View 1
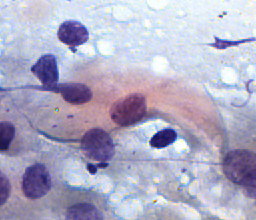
Pap test, conventional preparation, light microscopy.
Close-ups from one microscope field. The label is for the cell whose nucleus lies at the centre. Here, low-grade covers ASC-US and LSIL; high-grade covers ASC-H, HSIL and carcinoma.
Negative for intraepithelial lesion or malignancy (NILM).
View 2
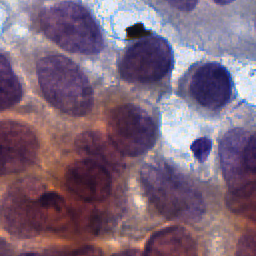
High-grade (ASC-H or worse).
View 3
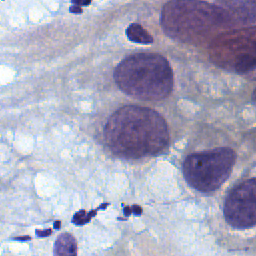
High-grade (ASC-H or worse).
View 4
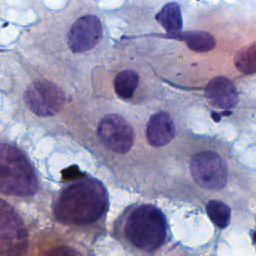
Interpretation: negative for intraepithelial lesion or malignancy (NILM).
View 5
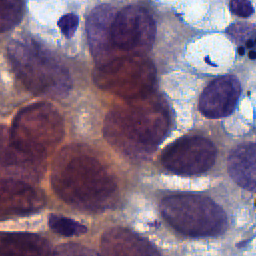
High-grade (ASC-H or worse).
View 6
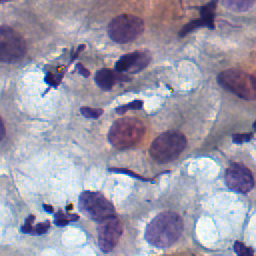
Seen here: negative for intraepithelial lesion or malignancy (NILM).